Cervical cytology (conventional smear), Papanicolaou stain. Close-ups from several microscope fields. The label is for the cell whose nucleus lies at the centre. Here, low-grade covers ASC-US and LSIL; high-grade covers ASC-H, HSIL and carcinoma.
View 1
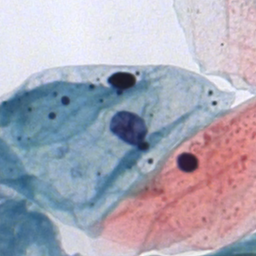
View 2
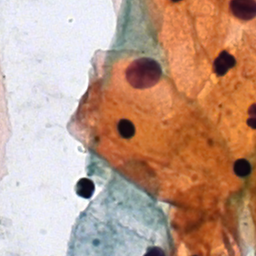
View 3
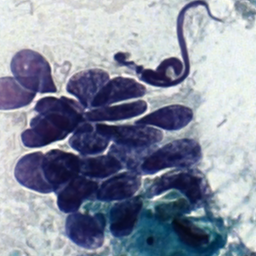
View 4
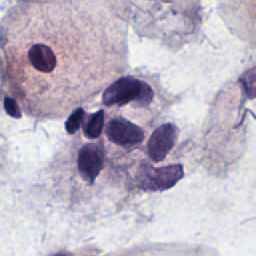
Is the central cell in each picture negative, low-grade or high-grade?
View 1: negative for intraepithelial lesion or malignancy (NILM)
View 2: negative for intraepithelial lesion or malignancy (NILM)
View 3: high-grade
View 4: negative for intraepithelial lesion or malignancy (NILM)